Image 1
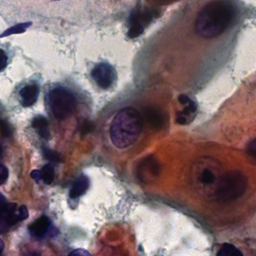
Cervical cytology (conventional smear), Papanicolaou stain.
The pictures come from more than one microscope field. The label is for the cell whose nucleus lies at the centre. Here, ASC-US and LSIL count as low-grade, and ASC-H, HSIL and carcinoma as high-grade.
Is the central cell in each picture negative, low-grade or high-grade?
Classified as atypical or low-grade squamous change (ASC-US or LSIL).
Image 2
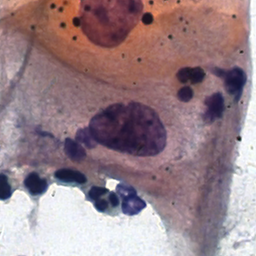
Interpretation: atypical or low-grade squamous change (ASC-US or LSIL).
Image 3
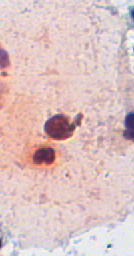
Interpretation: NILM.
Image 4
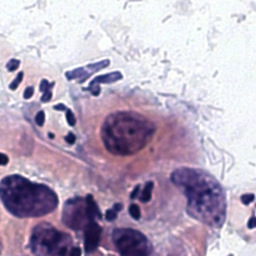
Read as atypical or low-grade squamous change (ASC-US or LSIL).
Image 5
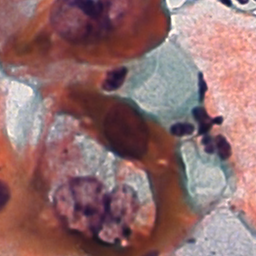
Atypical or low-grade squamous change (ASC-US or LSIL).